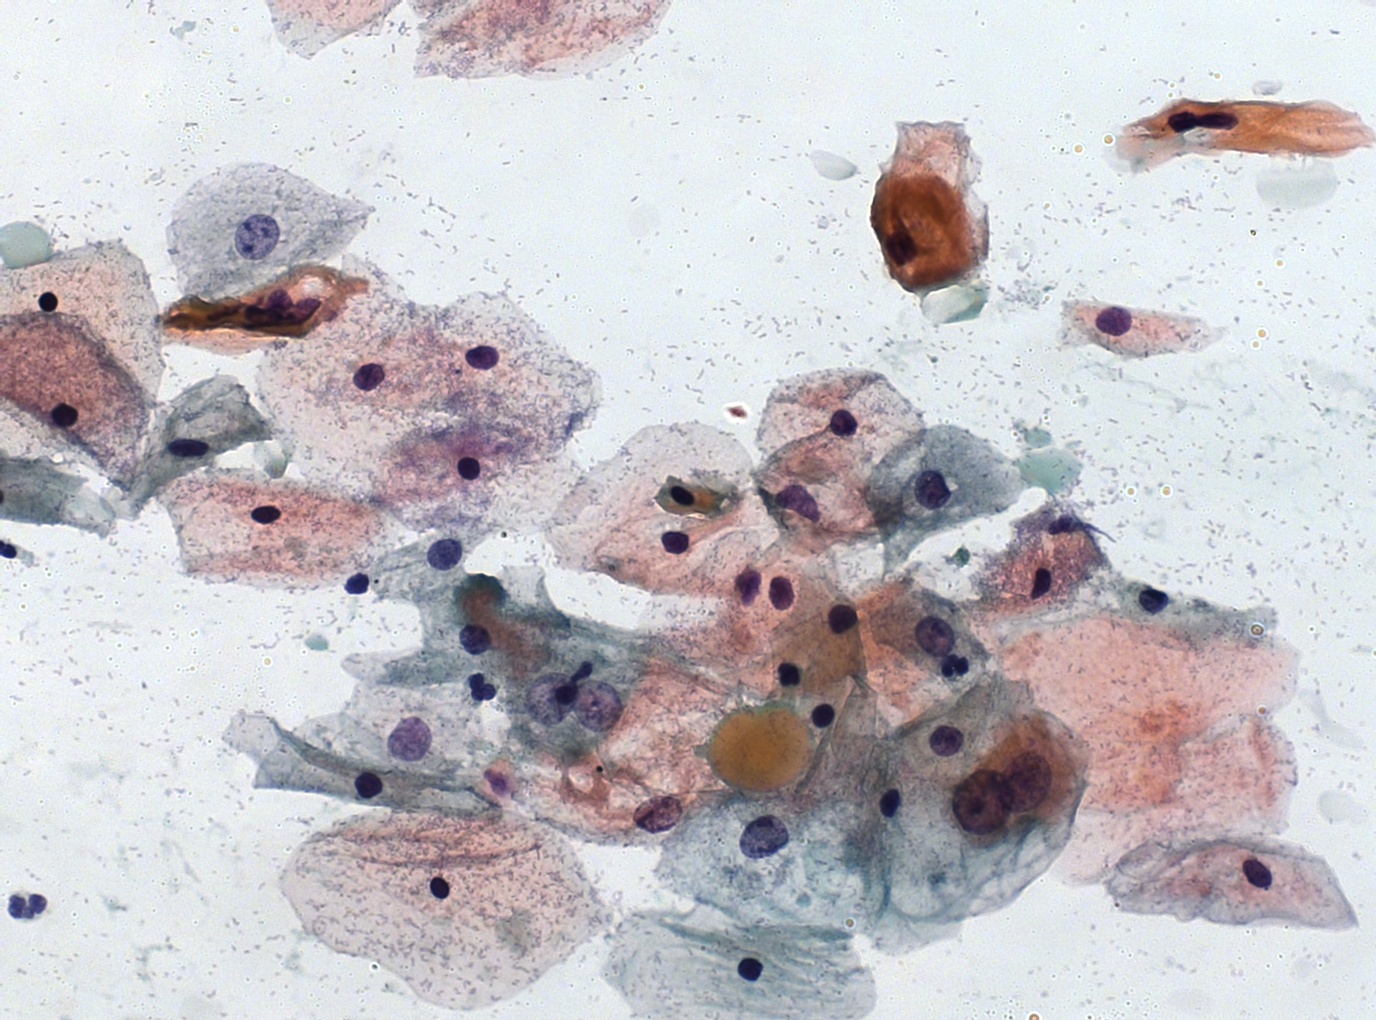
Pap test, conventional preparation, light microscopy.
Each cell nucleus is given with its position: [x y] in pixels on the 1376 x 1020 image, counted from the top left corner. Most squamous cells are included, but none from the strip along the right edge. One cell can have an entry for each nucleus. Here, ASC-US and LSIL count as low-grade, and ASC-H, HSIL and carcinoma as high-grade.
Low-grade range, ASC-US to LSIL: [1219 121]; [1182 122]; [255 236]; [900 246]; [282 311]; [933 488]; [797 497]; [939 637]; [552 692]; [599 706]; [413 736]; [945 737]; [1028 777]; [983 798]; [657 811]; [765 835]
Negative for intraepithelial lesion or malignancy (NILM): [48 300]; [1110 325]; [484 353]; [367 372]; [62 415]; [842 420]; [185 446]; [472 461]; [267 515]; [675 541]; [443 548]; [1040 581]; [748 586]; [783 595]; [1149 605]; [473 636]; [820 713]; [369 785]; [890 807]; [1259 876]; [434 886]; [755 962]
Listed nuclei by grade: 22 NILM and 16 low-grade.
Highest grade among these cells: atypical or low-grade squamous change (ASC-US or LSIL).